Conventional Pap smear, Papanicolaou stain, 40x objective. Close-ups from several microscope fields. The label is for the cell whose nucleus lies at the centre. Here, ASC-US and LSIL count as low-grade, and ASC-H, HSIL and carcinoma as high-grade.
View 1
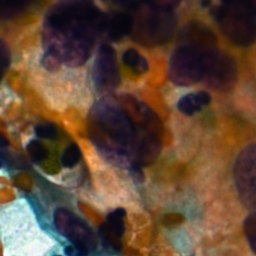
Grade: high-grade squamous abnormality (ASC-H, HSIL or carcinoma)
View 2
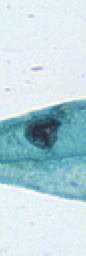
Grade: negative (NILM)
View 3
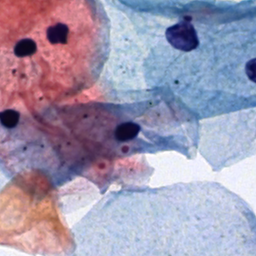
Grade: negative (NILM)
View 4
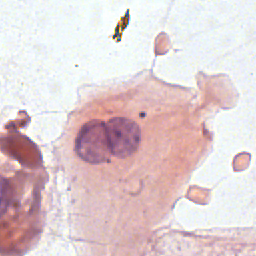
Grade: atypical or low-grade squamous change (ASC-US or LSIL)
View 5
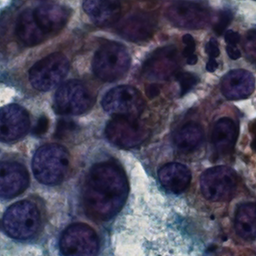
Grade: high-grade squamous abnormality (ASC-H, HSIL or carcinoma)
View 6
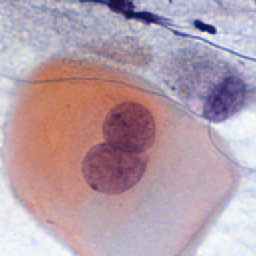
Grade: atypical or low-grade squamous change (ASC-US or LSIL)
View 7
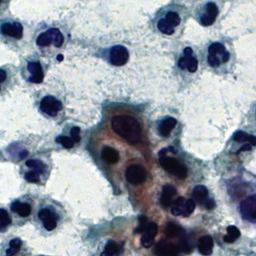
Grade: high-grade squamous abnormality (ASC-H, HSIL or carcinoma)
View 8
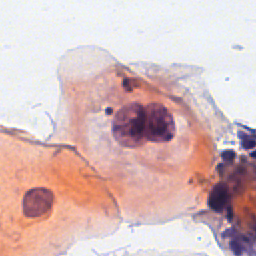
Grade: atypical or low-grade squamous change (ASC-US or LSIL)